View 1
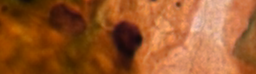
Conventional Pap smear, Papanicolaou stain, 40x objective.
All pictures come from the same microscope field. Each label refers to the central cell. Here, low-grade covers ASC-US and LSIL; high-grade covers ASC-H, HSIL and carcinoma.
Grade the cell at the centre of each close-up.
Negative for intraepithelial lesion or malignancy (NILM).
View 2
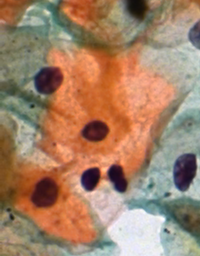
Classified as negative for intraepithelial lesion or malignancy (NILM).
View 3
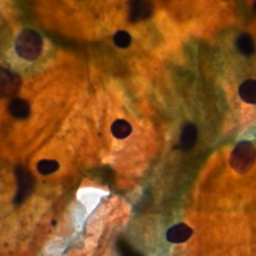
Read as negative for intraepithelial lesion or malignancy (NILM).